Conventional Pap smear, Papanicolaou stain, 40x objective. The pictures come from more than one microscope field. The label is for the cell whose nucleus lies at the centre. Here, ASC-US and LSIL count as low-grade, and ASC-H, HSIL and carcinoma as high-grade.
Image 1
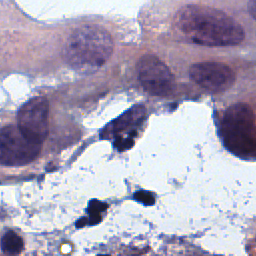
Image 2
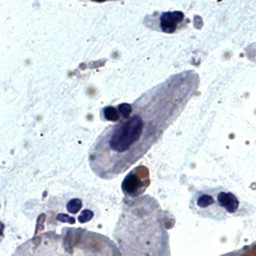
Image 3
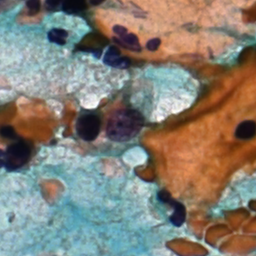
Image 1: high-grade
Image 2: negative for intraepithelial lesion or malignancy (NILM)
Image 3: high-grade